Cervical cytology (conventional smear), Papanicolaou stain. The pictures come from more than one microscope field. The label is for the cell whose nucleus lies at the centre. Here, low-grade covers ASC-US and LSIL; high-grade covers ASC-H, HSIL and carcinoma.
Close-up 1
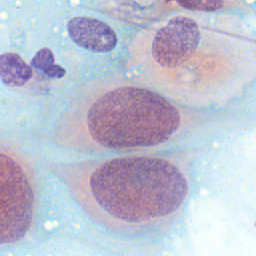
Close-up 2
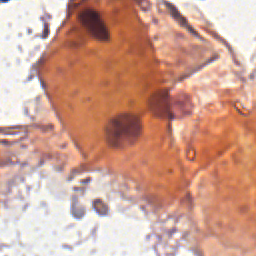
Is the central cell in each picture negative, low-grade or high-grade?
Close-up 1: high-grade squamous abnormality (ASC-H, HSIL or carcinoma)
Close-up 2: negative (NILM)